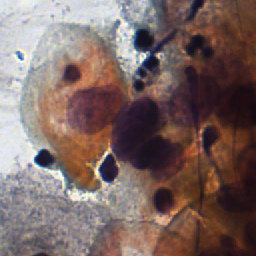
Cervical cytology (conventional smear), Papanicolaou stain.
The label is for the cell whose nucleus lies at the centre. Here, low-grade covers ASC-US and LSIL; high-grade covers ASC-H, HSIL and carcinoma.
Classified as high-grade squamous abnormality (ASC-H, HSIL or carcinoma).